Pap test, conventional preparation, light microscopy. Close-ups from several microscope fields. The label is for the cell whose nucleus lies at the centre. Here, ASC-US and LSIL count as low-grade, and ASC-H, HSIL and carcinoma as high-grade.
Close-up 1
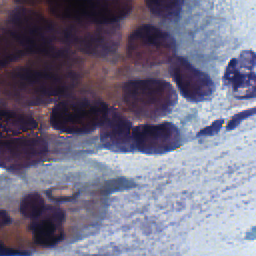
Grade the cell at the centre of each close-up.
Interpretation: high-grade.
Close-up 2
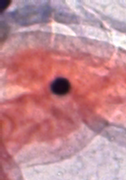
Classified as negative (NILM).
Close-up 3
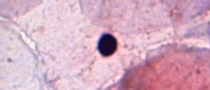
Seen here: negative (NILM).
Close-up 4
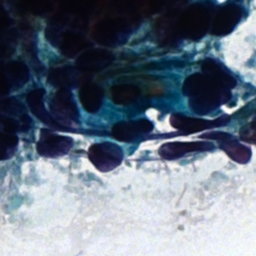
Interpretation: high-grade.